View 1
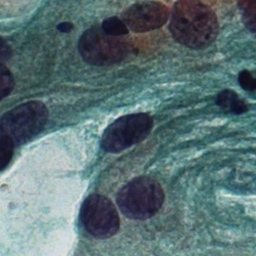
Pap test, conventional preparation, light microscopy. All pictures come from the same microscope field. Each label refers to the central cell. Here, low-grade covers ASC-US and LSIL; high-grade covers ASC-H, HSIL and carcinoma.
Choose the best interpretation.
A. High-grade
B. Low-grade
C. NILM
B. Low-grade
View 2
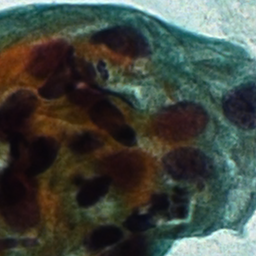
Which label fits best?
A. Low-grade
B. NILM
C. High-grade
C. High-grade
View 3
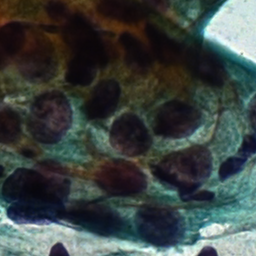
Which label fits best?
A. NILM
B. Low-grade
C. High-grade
C. High-grade